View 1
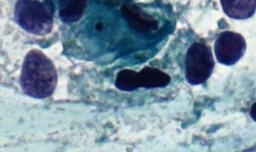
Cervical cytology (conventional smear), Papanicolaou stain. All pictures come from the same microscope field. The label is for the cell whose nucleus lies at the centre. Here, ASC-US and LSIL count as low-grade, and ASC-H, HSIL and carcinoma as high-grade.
Interpretation: high-grade (ASC-H or worse).
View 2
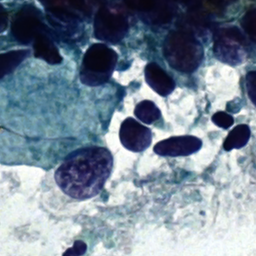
Classified as high-grade (ASC-H or worse).